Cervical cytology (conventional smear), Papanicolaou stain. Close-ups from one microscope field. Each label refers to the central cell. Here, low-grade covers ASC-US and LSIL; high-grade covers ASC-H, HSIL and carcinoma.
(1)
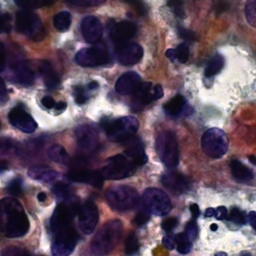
High-grade range, ASC-H to squamous cell carcinoma.
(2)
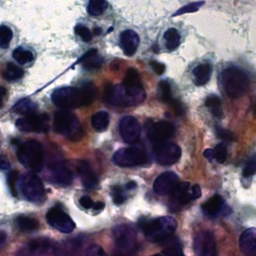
Seen here: high-grade range, ASC-H to squamous cell carcinoma.
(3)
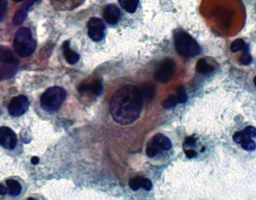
Seen here: low-grade (ASC-US or LSIL).
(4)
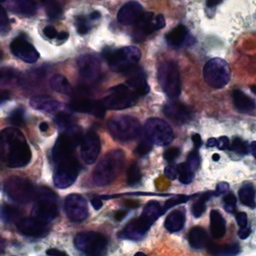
Seen here: high-grade range, ASC-H to squamous cell carcinoma.
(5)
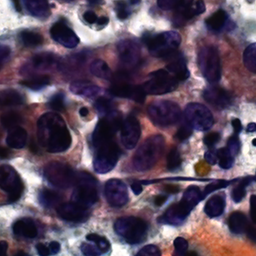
Interpretation: high-grade range, ASC-H to squamous cell carcinoma.
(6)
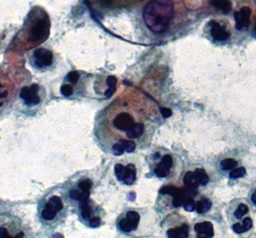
Read as low-grade (ASC-US or LSIL).